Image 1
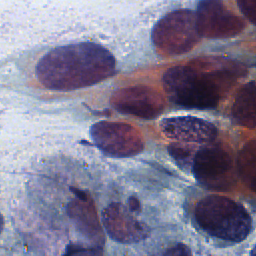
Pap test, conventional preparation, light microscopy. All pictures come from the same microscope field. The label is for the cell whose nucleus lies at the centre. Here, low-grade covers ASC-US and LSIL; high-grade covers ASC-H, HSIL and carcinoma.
Grade: high-grade (ASC-H or worse)
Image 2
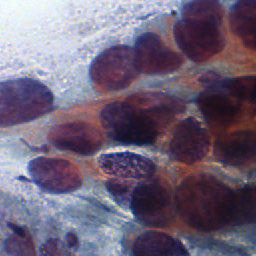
Grade: high-grade (ASC-H or worse)
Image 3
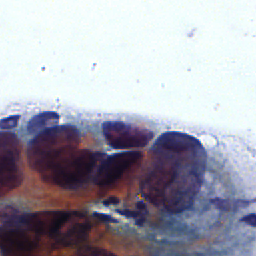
Grade: high-grade (ASC-H or worse)
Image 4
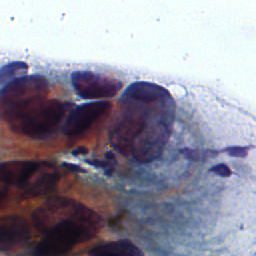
Grade: high-grade (ASC-H or worse)
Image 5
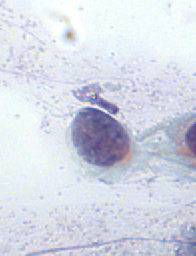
Grade: high-grade (ASC-H or worse)